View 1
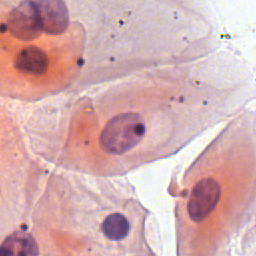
Papanicolaou-stained cervical smear at high power.
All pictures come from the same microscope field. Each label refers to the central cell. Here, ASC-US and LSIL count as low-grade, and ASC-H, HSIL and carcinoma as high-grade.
Interpretation: low-grade range, ASC-US to LSIL.
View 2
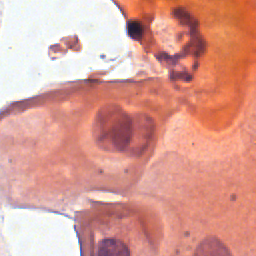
Low-grade range, ASC-US to LSIL.
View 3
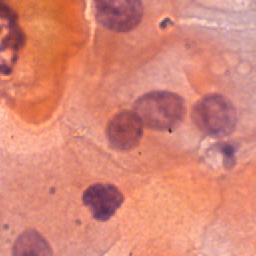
Seen here: low-grade range, ASC-US to LSIL.
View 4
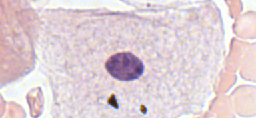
Classified as NILM.